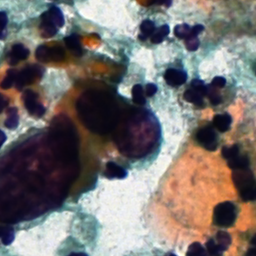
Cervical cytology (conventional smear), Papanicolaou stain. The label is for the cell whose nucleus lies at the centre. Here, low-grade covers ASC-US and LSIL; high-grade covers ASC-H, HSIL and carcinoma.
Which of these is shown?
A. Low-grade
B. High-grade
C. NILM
B. High-grade